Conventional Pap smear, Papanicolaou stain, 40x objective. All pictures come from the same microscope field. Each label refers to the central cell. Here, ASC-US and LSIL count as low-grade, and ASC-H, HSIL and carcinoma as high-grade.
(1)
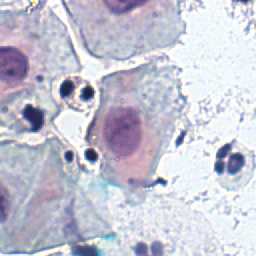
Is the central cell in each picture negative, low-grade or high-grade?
Classified as negative (NILM).
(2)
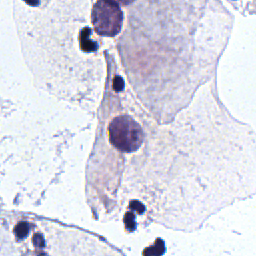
Classified as negative (NILM).
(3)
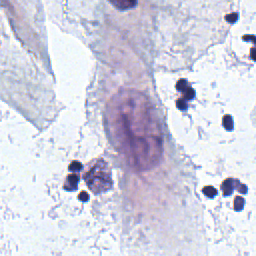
Seen here: low-grade range, ASC-US to LSIL.
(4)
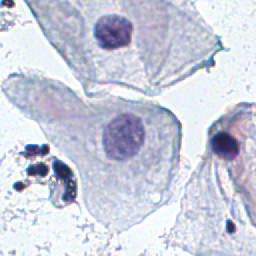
Classified as negative (NILM).
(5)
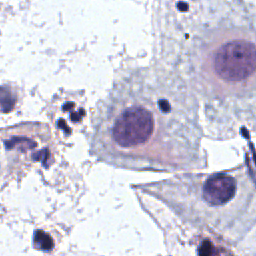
Seen here: negative (NILM).
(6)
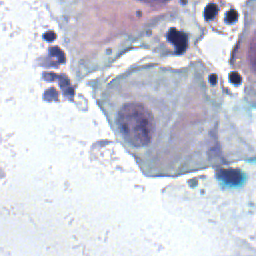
Seen here: negative (NILM).
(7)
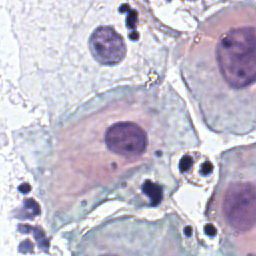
Read as negative (NILM).
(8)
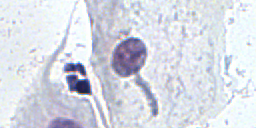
Seen here: negative (NILM).